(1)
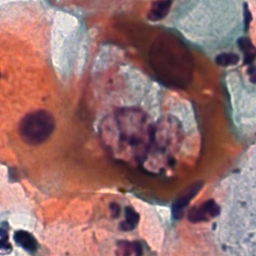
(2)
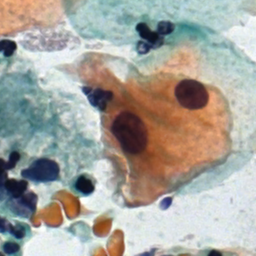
Pap test, conventional preparation, light microscopy.
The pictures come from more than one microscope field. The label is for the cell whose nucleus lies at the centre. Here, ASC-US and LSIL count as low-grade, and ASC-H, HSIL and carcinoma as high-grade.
Image 1: low-grade range, ASC-US to LSIL
Image 2: negative (NILM)